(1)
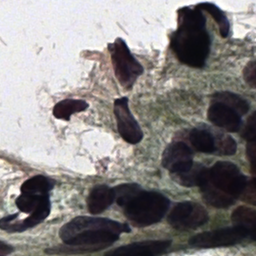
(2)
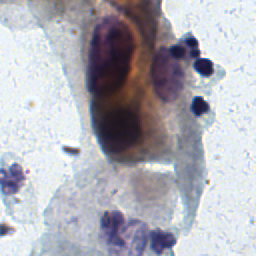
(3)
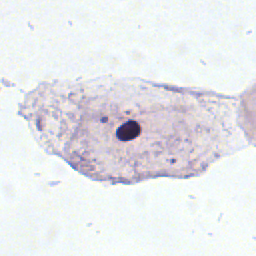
Conventional Pap smear, Papanicolaou stain, 40x objective.
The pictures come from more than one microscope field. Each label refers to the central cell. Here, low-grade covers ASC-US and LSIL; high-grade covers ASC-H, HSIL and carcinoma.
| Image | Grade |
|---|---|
| 1 | high-grade |
| 2 | low-grade |
| 3 | negative (NILM) |